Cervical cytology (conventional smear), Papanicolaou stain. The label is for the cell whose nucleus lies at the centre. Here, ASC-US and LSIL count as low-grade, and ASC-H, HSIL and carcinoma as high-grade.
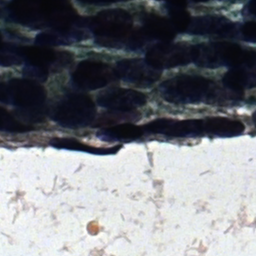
Classified as high-grade (ASC-H or worse).